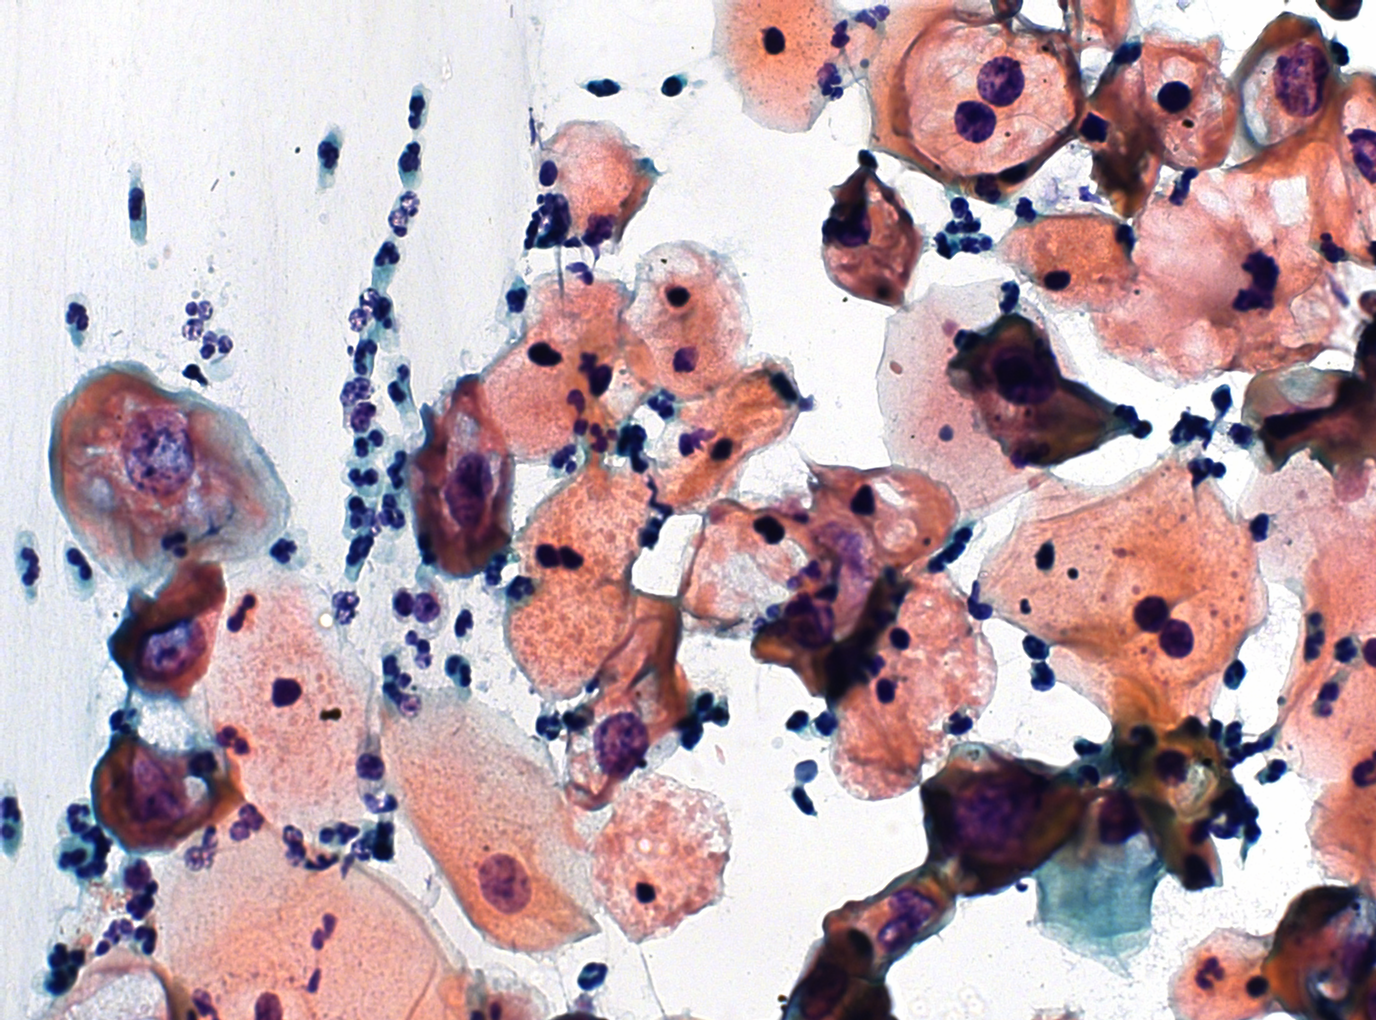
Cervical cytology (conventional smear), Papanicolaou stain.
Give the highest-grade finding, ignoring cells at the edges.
Low-grade (ASC-US or LSIL).
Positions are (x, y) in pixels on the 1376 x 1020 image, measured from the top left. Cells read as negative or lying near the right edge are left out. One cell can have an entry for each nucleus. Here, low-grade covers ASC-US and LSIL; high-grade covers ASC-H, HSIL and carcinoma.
Low-grade range, ASC-US to LSIL: (1005, 76); (1184, 97); (974, 117); (1097, 125); (852, 222); (1265, 269); (1258, 298); (1028, 373); (164, 455); (479, 468); (463, 500); (866, 500); (774, 525); (839, 542); (1156, 615); (812, 622); (1178, 638); (168, 648); (622, 744); (148, 792); (993, 809); (1120, 815); (506, 880); (920, 903); (900, 931); (827, 990)